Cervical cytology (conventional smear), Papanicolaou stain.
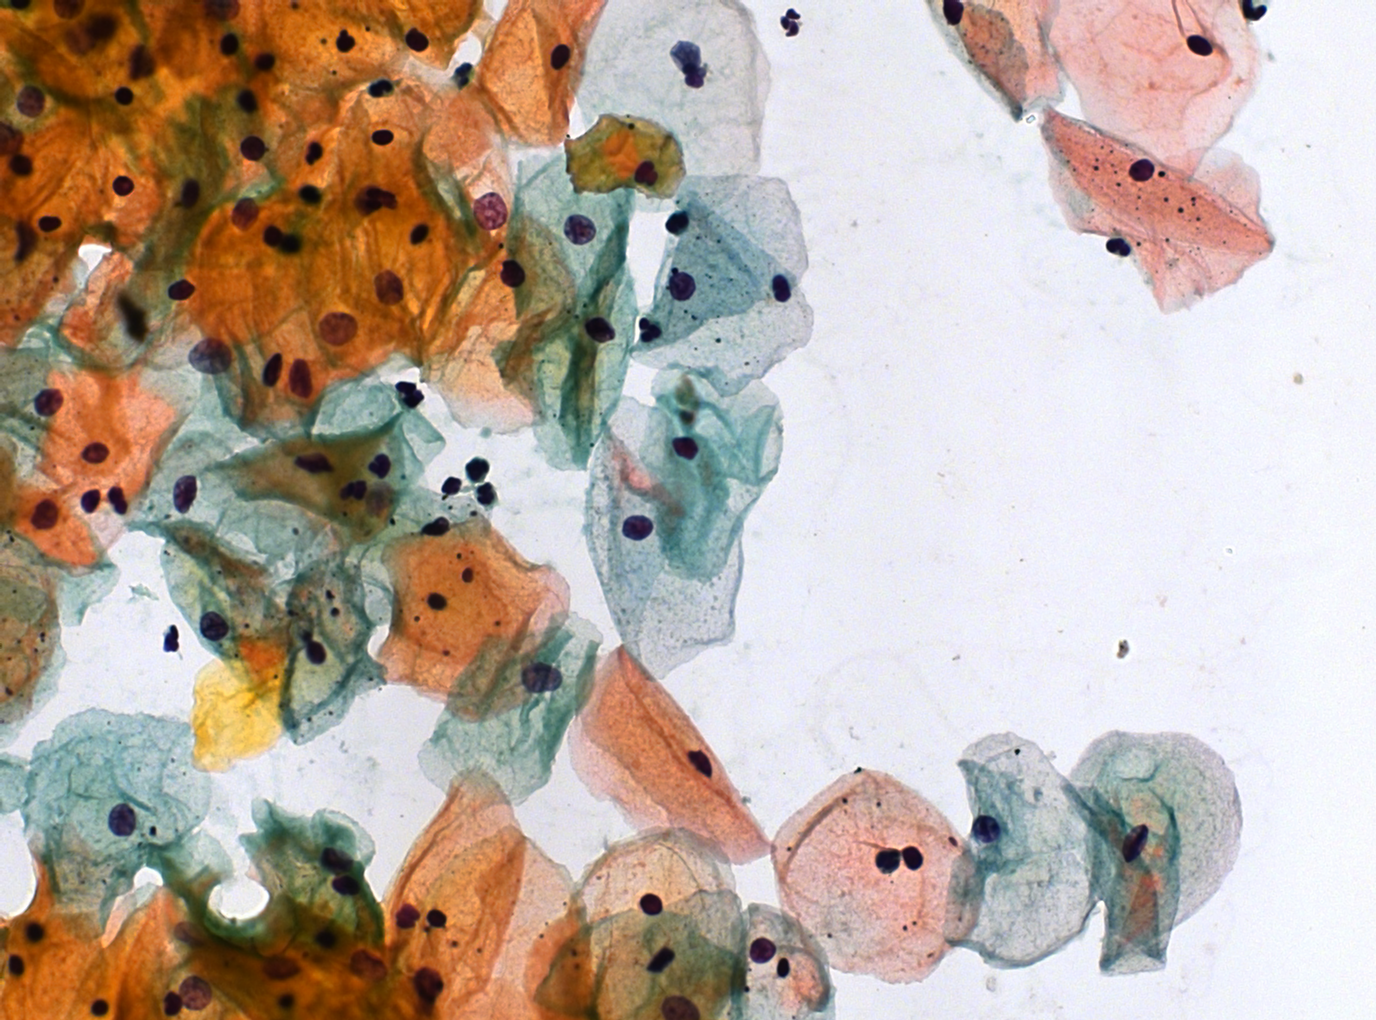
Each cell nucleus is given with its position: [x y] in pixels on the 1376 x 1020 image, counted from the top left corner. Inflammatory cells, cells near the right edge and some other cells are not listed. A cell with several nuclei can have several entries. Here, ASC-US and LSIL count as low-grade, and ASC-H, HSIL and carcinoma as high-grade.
- [957 8]: NILM
- [423 36]: NILM
- [345 40]: NILM
- [232 44]: NILM
- [1203 45]: NILM
- [565 48]: NILM
- [690 52]: NILM
- [124 94]: NILM
- [32 96]: NILM
- [13 135]: NILM
- [392 138]: NILM
- [256 143]: NILM
- [25 164]: NILM
- [1145 169]: NILM
- [130 185]: NILM
- [493 207]: NILM
- [248 215]: NILM
- [587 219]: NILM
- [54 226]: NILM
- [420 229]: NILM
- [510 267]: NILM
- [688 282]: NILM
- [785 285]: NILM
- [180 287]: NILM
- [346 320]: NILM
- [600 324]: NILM
- [210 351]: NILM
- [275 371]: NILM
- [304 380]: NILM
- [47 398]: NILM
- [688 449]: NILM
- [100 450]: NILM
- [317 462]: NILM
- [187 489]: NILM
- [47 512]: NILM
- [640 524]: NILM
- [437 598]: NILM
- [214 627]: NILM
- [319 653]: NILM
- [550 675]: NILM
- [702 760]: NILM
- [123 817]: NILM
- [985 827]: NILM
- [1143 841]: NILM
- [918 859]: NILM
- [345 882]: NILM
- [652 901]: NILM
- [438 916]: NILM
- [36 929]: NILM
- [767 947]: NILM
- [661 959]: NILM
- [281 962]: NILM
- [375 965]: NILM
- [17 966]: NILM
- [786 967]: NILM
- [429 983]: NILM
- [201 991]: NILM
- [100 1007]: NILM
- [681 1013]: NILM
Listed nuclei by grade: 59 NILM.
Highest grade among these cells: NILM.